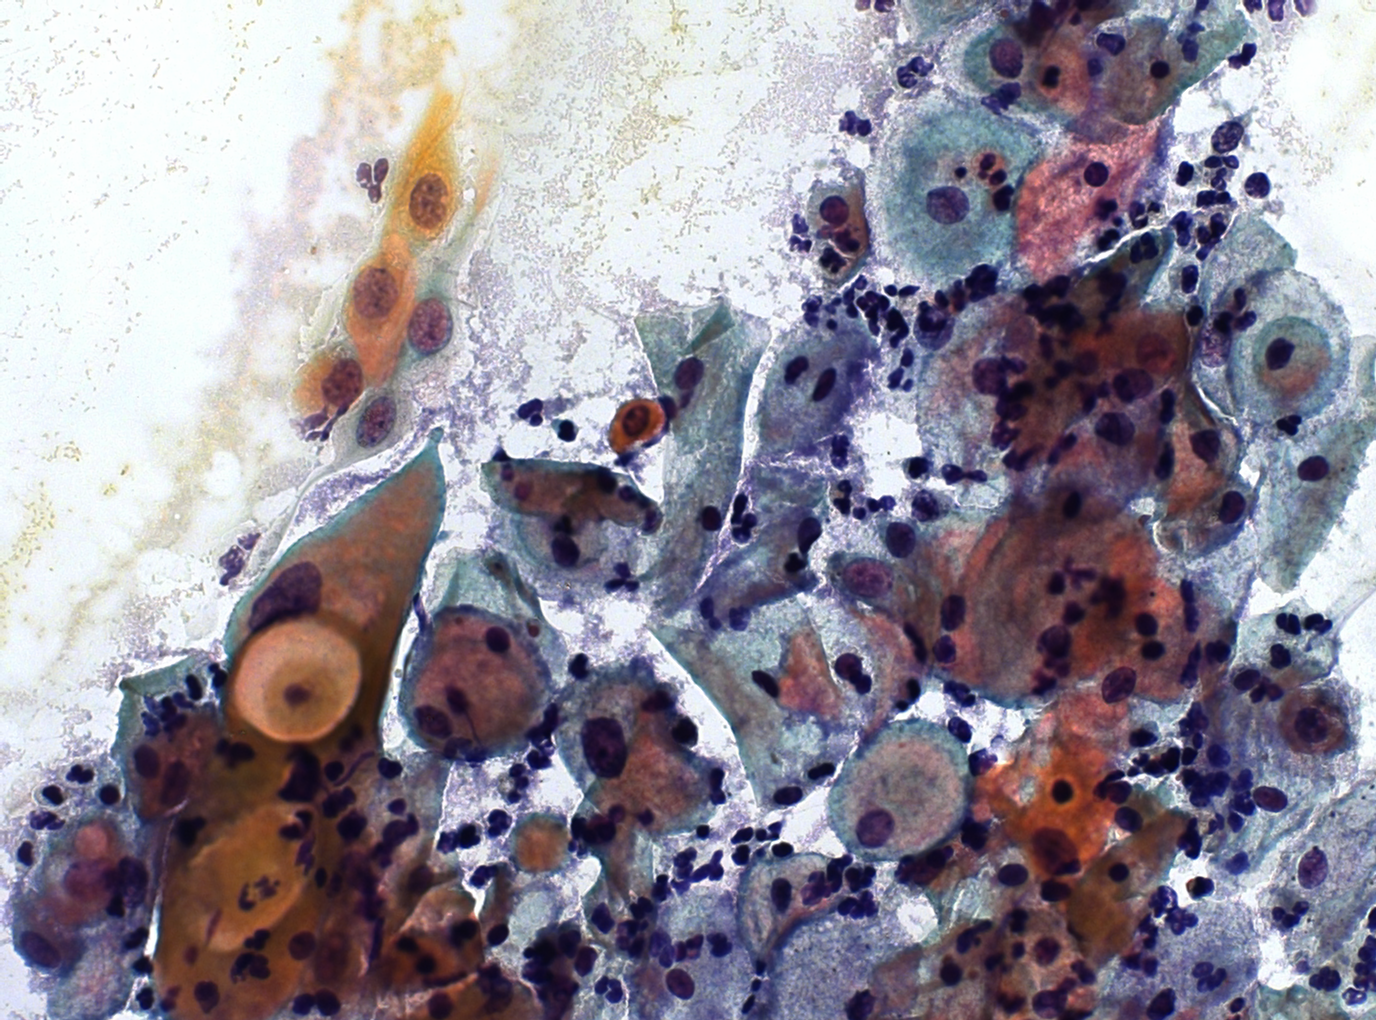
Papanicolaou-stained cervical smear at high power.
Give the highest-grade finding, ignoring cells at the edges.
Atypical or low-grade squamous change (ASC-US or LSIL).
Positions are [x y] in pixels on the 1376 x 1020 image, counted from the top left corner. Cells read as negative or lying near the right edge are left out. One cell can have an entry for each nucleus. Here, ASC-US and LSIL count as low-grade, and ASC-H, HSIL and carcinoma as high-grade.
- [290 598]: atypical or low-grade squamous change (ASC-US or LSIL)
- [605 745]: atypical or low-grade squamous change (ASC-US or LSIL)